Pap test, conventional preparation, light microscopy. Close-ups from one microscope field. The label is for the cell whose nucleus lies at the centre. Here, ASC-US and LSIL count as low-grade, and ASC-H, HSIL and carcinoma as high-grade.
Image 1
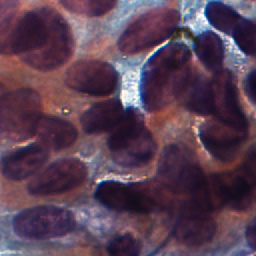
Grade: high-grade
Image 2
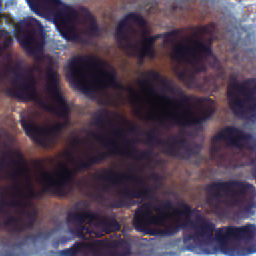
Grade: high-grade
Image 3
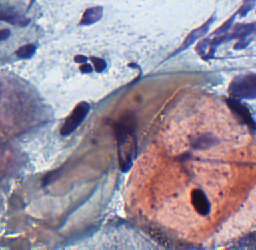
Grade: negative (NILM)